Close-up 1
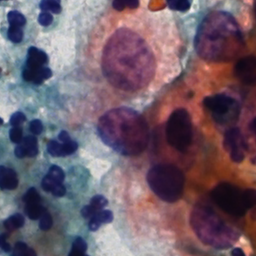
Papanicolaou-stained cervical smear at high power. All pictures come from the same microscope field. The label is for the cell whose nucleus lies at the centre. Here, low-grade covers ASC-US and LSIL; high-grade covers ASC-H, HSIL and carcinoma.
High-grade.
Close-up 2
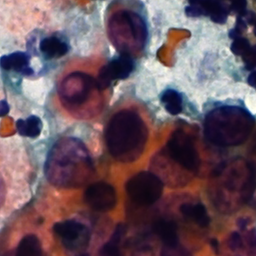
High-grade.
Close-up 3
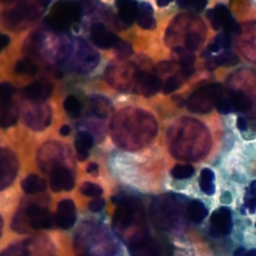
Classified as high-grade.
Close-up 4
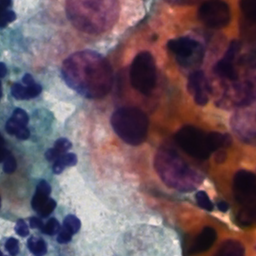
Seen here: high-grade.
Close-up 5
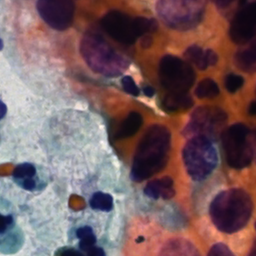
Read as high-grade.
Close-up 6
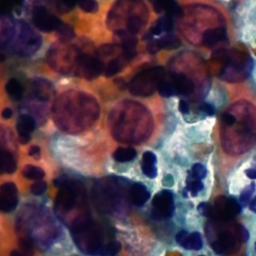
Classified as high-grade.
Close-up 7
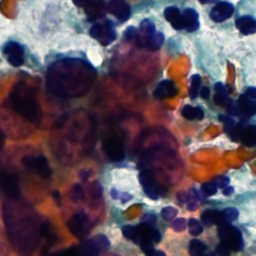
High-grade.
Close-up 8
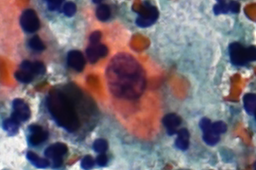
Classified as negative for intraepithelial lesion or malignancy (NILM).